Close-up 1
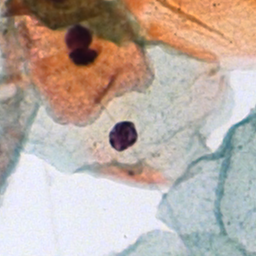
Cervical cytology (conventional smear), Papanicolaou stain.
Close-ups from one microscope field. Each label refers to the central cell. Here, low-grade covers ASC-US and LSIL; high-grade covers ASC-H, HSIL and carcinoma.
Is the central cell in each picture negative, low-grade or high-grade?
Negative for intraepithelial lesion or malignancy (NILM).
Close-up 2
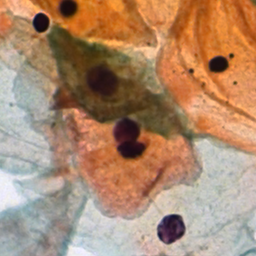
Interpretation: negative for intraepithelial lesion or malignancy (NILM).
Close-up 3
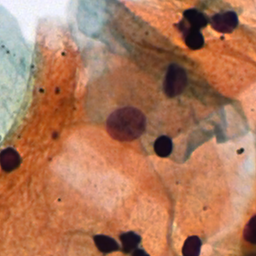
Classified as negative for intraepithelial lesion or malignancy (NILM).